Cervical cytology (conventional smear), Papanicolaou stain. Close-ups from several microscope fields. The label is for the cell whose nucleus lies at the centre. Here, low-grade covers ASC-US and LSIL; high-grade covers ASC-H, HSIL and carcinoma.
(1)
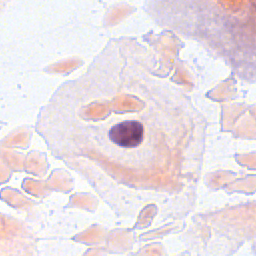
Interpretation: negative (NILM).
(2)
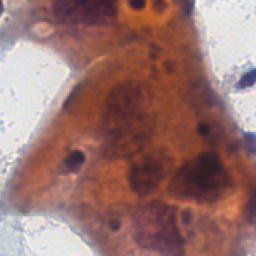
Interpretation: low-grade range, ASC-US to LSIL.
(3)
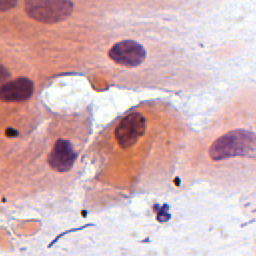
Seen here: negative (NILM).
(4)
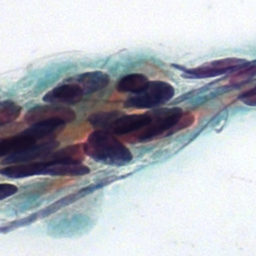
Classified as high-grade (ASC-H or worse).
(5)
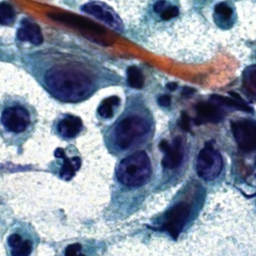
Classified as high-grade (ASC-H or worse).